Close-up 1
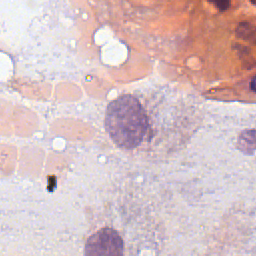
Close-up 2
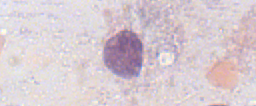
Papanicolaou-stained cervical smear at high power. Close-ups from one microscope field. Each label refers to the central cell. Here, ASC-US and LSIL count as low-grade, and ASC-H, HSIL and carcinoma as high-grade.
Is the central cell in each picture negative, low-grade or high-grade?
Close-up 1: negative (NILM)
Close-up 2: negative (NILM)